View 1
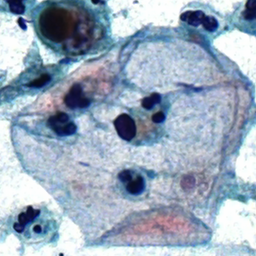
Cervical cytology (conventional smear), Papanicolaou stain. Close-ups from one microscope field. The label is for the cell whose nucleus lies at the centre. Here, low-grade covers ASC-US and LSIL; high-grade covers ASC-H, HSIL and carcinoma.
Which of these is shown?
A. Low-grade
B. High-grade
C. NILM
C. NILM
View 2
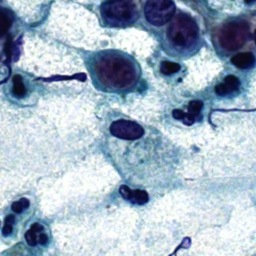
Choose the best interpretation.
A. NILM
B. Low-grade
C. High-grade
B. Low-grade